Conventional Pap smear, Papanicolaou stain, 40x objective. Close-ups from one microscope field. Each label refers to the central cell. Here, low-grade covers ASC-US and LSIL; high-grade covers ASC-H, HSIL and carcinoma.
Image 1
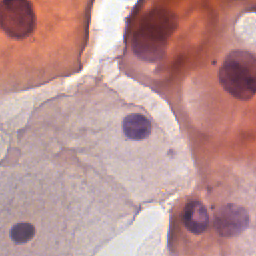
Grade: negative (NILM)
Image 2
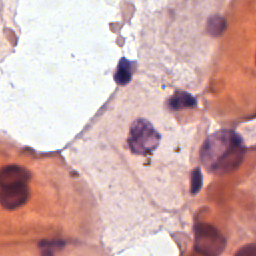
Grade: negative (NILM)